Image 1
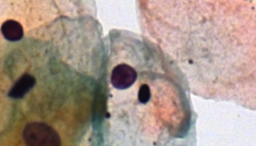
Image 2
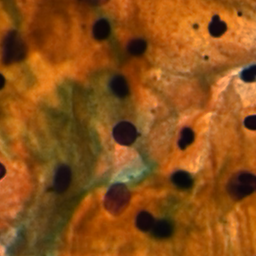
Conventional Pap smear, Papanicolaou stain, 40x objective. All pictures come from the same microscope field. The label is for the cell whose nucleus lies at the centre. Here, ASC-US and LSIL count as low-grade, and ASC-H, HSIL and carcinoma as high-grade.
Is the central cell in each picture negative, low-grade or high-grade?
Image 1: NILM
Image 2: NILM